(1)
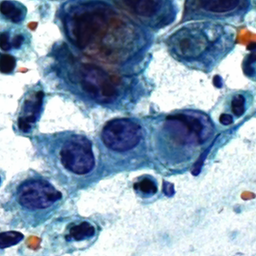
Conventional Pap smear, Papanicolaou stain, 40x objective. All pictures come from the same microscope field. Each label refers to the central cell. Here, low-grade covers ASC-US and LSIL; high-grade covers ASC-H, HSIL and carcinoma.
{"grade": "high-grade"}
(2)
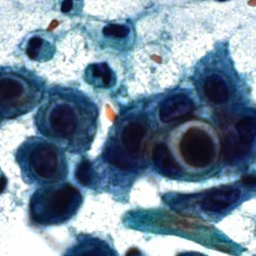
{"grade": "high-grade"}
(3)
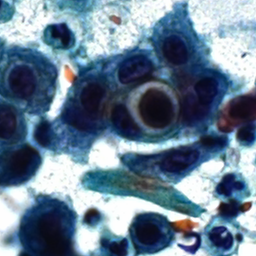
{"grade": "high-grade"}
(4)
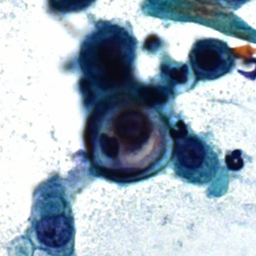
{"grade": "high-grade"}
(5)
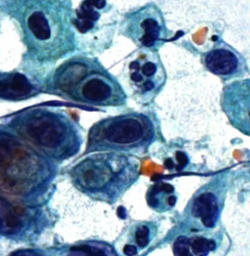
{"grade": "high-grade"}